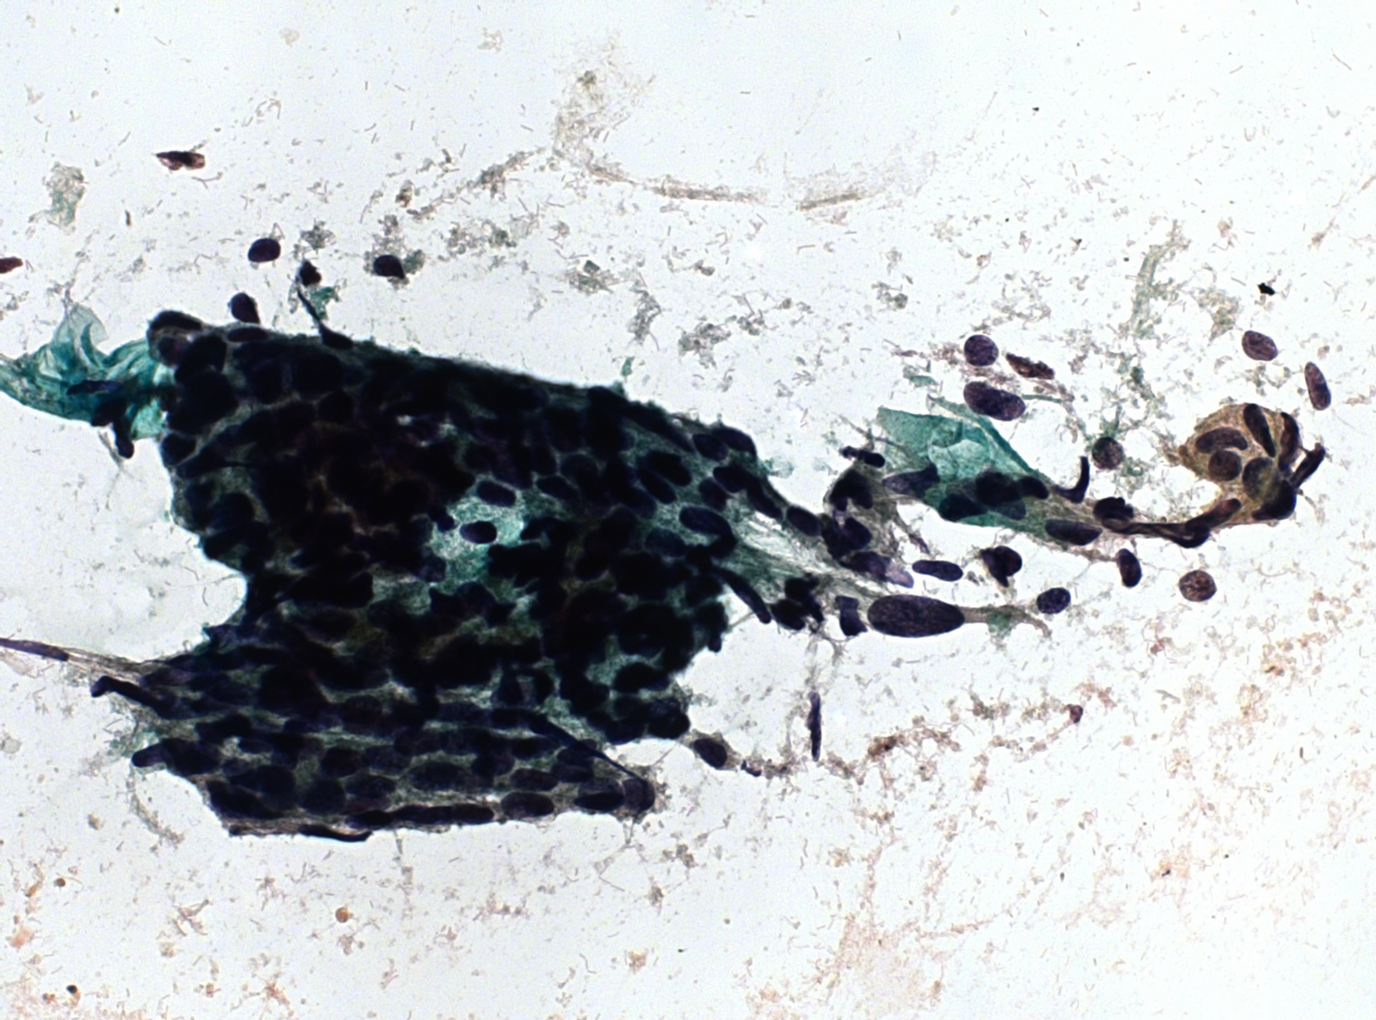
Pap test, conventional preparation, light microscopy.
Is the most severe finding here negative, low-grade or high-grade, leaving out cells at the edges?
High-grade squamous abnormality (ASC-H, HSIL or carcinoma).
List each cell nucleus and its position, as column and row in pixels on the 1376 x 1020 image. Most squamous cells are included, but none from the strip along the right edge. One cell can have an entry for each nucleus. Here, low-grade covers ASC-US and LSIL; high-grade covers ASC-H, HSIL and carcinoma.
High-grade (ASC-H or worse): column 265, row 246; column 394, row 263; column 242, row 306; column 175, row 321; column 336, row 340; column 175, row 343; column 997, row 403; column 110, row 414; column 733, row 436; column 1219, row 438; column 708, row 441; column 187, row 448; column 1108, row 448; column 537, row 454; column 197, row 463; column 1227, row 465; column 513, row 466; column 587, row 468; column 678, row 469; column 737, row 476; column 557, row 485; column 660, row 486; column 863, row 488; column 717, row 494; column 768, row 501; column 1213, row 517; column 805, row 520; column 705, row 521; column 479, row 531; column 1073, row 534; column 938, row 565; column 1134, row 568; column 1195, row 585; column 745, row 589; column 1053, row 597; column 468, row 598; column 386, row 611; column 910, row 614; column 788, row 615; column 183, row 664; column 126, row 689; column 520, row 698; column 363, row 705; column 188, row 710; column 255, row 738; column 419, row 740; column 462, row 743; column 530, row 749; column 712, row 749; column 156, row 754; column 387, row 758; column 352, row 759; column 494, row 763; column 195, row 764; column 574, row 769; column 542, row 776; column 263, row 779; column 433, row 779; column 377, row 785; column 325, row 791; column 634, row 794; column 250, row 798; column 610, row 798; column 527, row 804; column 377, row 815; column 477, row 815
NILM: column 1000, row 493